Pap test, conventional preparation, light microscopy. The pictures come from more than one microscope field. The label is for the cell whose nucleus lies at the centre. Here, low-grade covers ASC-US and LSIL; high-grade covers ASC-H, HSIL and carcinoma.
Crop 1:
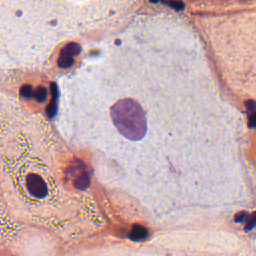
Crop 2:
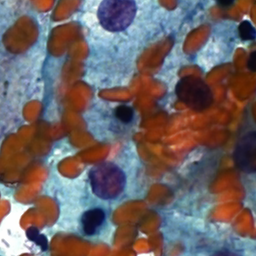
Crop 1: negative (NILM)
Crop 2: negative (NILM)